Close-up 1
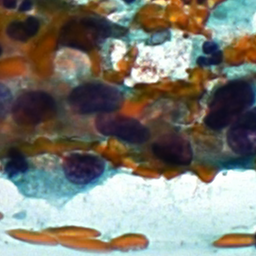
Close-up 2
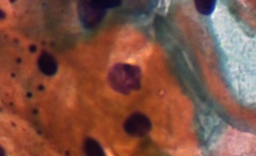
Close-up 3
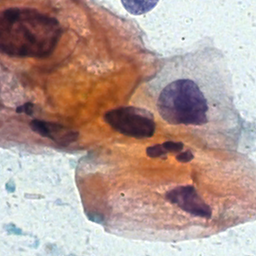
Papanicolaou-stained cervical smear at high power.
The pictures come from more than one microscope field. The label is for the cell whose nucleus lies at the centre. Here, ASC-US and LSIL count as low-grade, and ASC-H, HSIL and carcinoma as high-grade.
Close-up 1: high-grade (ASC-H or worse)
Close-up 2: NILM
Close-up 3: low-grade (ASC-US or LSIL)